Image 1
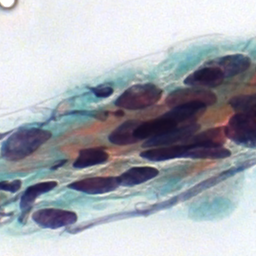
Cervical cytology (conventional smear), Papanicolaou stain.
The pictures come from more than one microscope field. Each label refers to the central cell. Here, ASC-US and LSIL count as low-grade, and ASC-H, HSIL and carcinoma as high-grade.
Read as high-grade.
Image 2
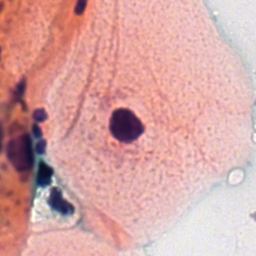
Read as negative (NILM).
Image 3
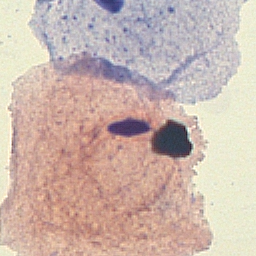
Interpretation: negative (NILM).
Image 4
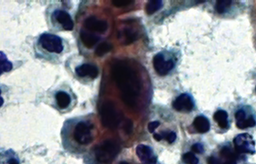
Seen here: high-grade.
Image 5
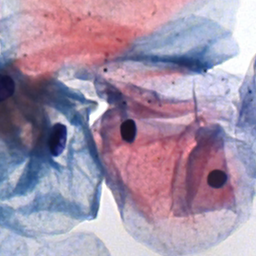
Read as negative (NILM).
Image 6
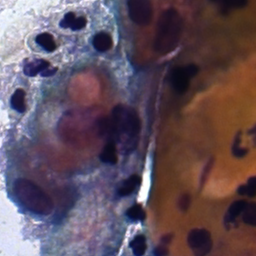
Interpretation: negative (NILM).